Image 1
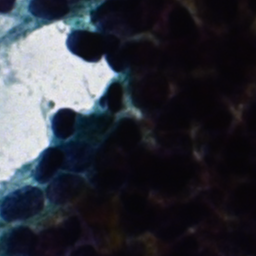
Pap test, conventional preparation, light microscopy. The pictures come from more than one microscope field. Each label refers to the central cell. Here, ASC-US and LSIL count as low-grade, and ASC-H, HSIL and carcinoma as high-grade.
Read as high-grade.
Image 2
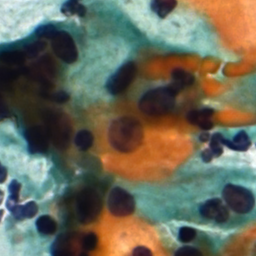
Interpretation: NILM.
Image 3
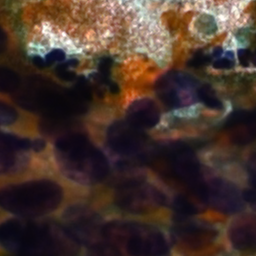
Read as high-grade.